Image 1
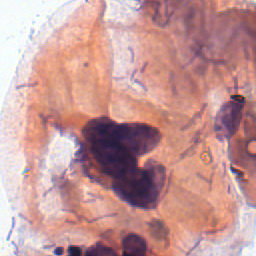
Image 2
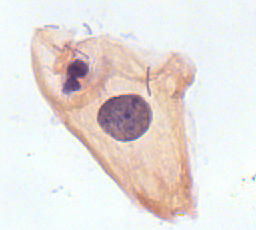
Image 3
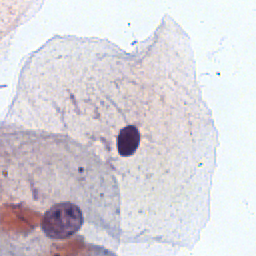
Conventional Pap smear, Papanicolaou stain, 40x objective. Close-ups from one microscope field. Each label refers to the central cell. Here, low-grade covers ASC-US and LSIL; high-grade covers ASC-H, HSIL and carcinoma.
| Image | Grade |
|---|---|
| 1 | low-grade |
| 2 | low-grade |
| 3 | NILM |